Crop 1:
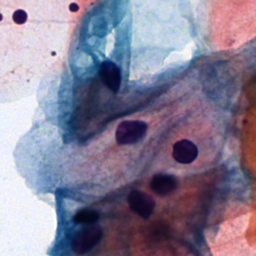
Papanicolaou-stained cervical smear at high power.
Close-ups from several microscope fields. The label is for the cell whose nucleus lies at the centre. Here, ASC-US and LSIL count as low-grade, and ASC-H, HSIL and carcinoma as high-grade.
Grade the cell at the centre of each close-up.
Seen here: NILM.
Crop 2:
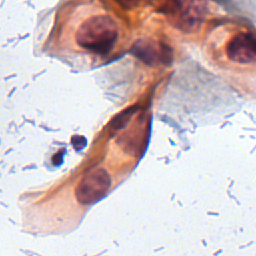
Read as low-grade.
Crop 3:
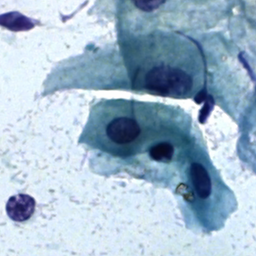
Read as NILM.
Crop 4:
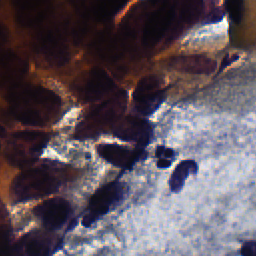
Classified as high-grade (ASC-H or worse).
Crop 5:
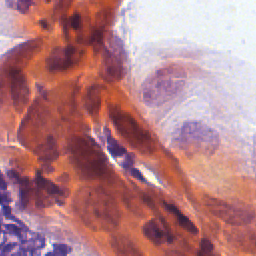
Seen here: low-grade.